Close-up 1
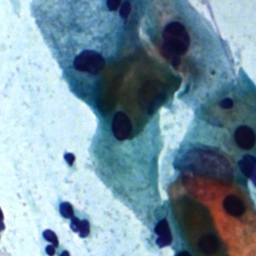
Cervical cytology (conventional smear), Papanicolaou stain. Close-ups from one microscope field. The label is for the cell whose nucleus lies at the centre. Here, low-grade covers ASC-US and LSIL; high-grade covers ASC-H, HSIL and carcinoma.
Interpretation: NILM.
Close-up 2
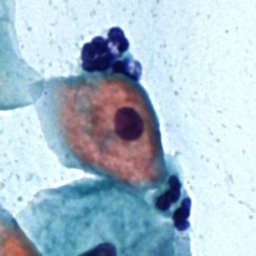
Seen here: NILM.
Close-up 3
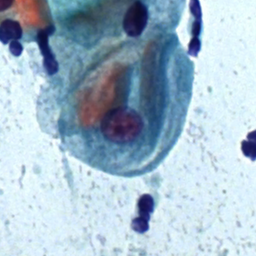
Interpretation: NILM.
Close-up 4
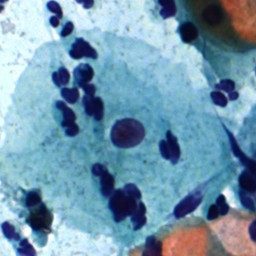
Classified as NILM.
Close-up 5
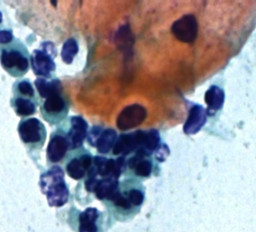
NILM.